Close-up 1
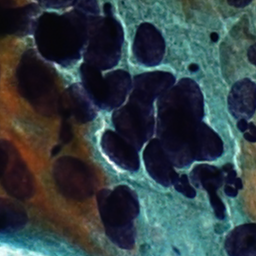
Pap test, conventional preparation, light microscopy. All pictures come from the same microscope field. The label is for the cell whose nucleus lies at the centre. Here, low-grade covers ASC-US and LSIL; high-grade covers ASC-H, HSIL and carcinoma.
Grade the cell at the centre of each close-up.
High-grade squamous abnormality (ASC-H, HSIL or carcinoma).
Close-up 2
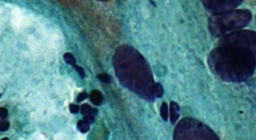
Classified as high-grade squamous abnormality (ASC-H, HSIL or carcinoma).
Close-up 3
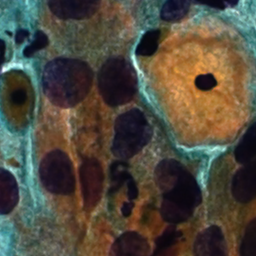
Classified as high-grade squamous abnormality (ASC-H, HSIL or carcinoma).
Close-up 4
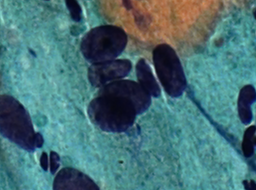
High-grade squamous abnormality (ASC-H, HSIL or carcinoma).
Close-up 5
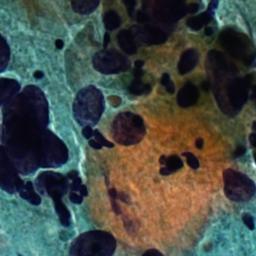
High-grade squamous abnormality (ASC-H, HSIL or carcinoma).
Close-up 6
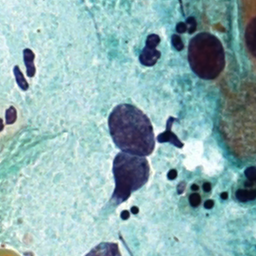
Seen here: high-grade squamous abnormality (ASC-H, HSIL or carcinoma).